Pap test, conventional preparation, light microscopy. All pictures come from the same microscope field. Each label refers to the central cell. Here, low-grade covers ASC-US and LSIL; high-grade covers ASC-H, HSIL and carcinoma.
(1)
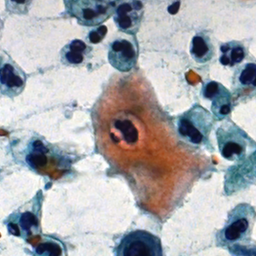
Read as atypical or low-grade squamous change (ASC-US or LSIL).
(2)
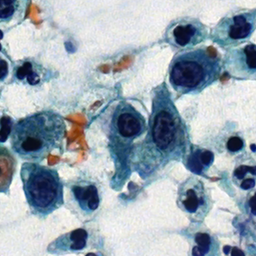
Interpretation: high-grade range, ASC-H to squamous cell carcinoma.
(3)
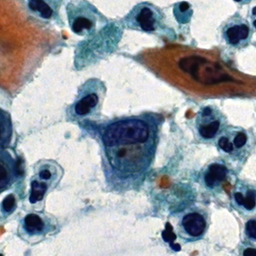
High-grade range, ASC-H to squamous cell carcinoma.